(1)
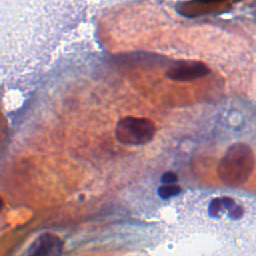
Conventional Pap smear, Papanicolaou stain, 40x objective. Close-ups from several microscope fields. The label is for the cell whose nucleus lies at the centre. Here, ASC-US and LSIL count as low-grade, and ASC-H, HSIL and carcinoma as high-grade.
Classified as negative for intraepithelial lesion or malignancy (NILM).
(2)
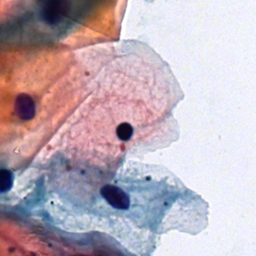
Interpretation: negative for intraepithelial lesion or malignancy (NILM).
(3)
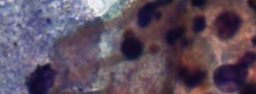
Interpretation: negative for intraepithelial lesion or malignancy (NILM).
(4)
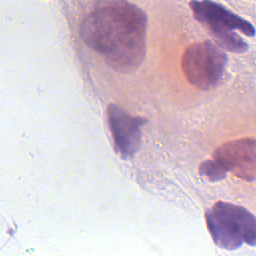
Read as low-grade.
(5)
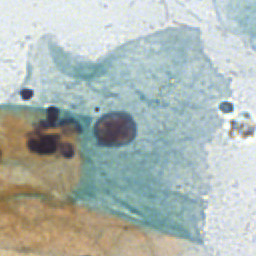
Seen here: negative for intraepithelial lesion or malignancy (NILM).